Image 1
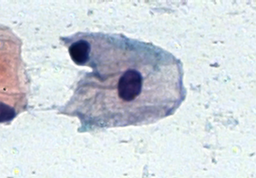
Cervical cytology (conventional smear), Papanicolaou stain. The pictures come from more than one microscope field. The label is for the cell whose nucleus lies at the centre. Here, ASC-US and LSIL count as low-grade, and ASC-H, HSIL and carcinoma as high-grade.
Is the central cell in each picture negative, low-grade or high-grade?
Read as negative (NILM).
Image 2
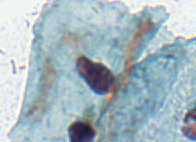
Interpretation: negative (NILM).
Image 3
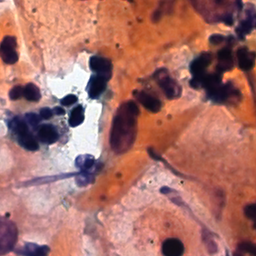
Interpretation: atypical or low-grade squamous change (ASC-US or LSIL).
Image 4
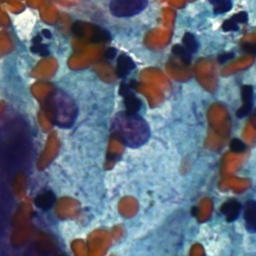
Interpretation: negative (NILM).
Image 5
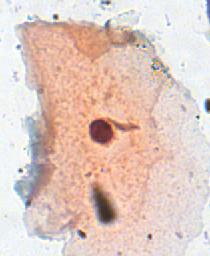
Read as negative (NILM).
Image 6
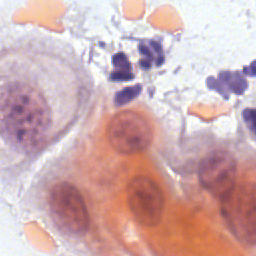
Classified as negative (NILM).